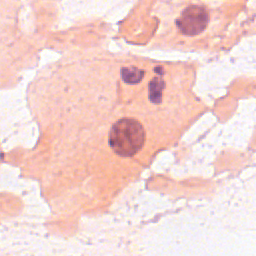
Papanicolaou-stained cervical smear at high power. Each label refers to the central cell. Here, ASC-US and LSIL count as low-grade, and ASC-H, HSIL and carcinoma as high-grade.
{"grade": "NILM"}